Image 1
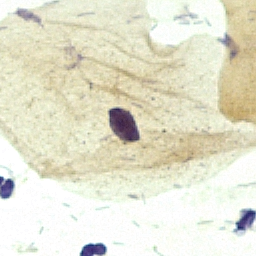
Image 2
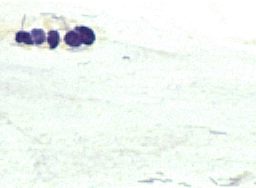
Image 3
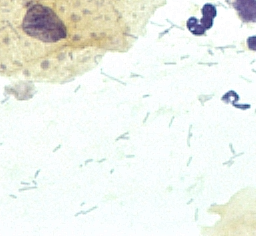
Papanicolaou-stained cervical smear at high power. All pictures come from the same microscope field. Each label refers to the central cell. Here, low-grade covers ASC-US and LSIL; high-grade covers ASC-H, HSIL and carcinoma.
Image 1: negative for intraepithelial lesion or malignancy (NILM)
Image 2: negative for intraepithelial lesion or malignancy (NILM)
Image 3: negative for intraepithelial lesion or malignancy (NILM)